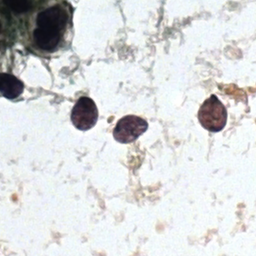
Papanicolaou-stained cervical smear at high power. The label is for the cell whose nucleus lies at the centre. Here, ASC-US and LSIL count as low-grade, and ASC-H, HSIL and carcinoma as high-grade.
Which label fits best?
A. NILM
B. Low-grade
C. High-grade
C. High-grade